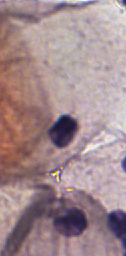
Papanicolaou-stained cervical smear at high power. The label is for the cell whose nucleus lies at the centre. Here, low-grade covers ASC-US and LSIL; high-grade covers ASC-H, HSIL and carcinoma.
Seen here: NILM.